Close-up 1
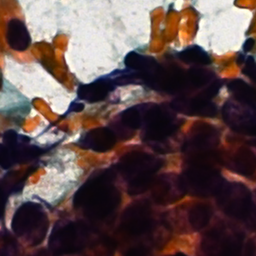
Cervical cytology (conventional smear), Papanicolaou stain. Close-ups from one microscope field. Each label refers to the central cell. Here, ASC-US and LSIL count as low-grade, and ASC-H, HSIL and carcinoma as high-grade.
Read as high-grade.
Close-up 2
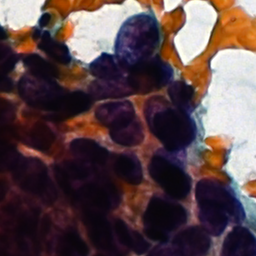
Seen here: high-grade.
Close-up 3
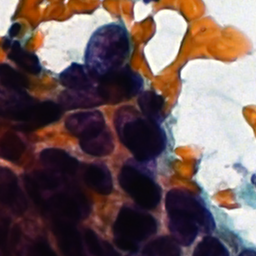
Interpretation: high-grade.
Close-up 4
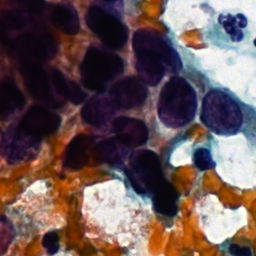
Seen here: high-grade.
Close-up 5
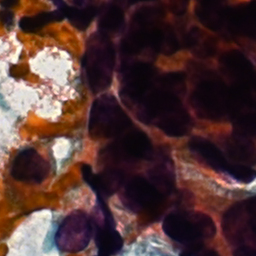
Interpretation: high-grade.